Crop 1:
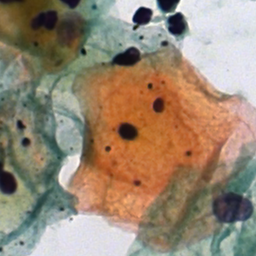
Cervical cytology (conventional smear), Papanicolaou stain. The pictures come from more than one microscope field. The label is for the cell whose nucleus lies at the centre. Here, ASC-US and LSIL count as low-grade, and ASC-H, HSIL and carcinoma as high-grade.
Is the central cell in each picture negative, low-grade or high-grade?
Classified as negative for intraepithelial lesion or malignancy (NILM).
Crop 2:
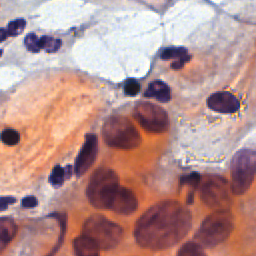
Read as negative for intraepithelial lesion or malignancy (NILM).
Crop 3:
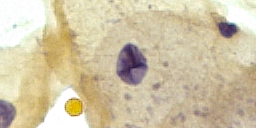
Read as negative for intraepithelial lesion or malignancy (NILM).